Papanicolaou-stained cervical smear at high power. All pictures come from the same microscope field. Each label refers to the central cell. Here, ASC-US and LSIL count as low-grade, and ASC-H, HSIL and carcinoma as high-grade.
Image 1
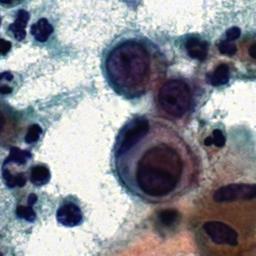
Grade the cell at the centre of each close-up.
Classified as high-grade range, ASC-H to squamous cell carcinoma.
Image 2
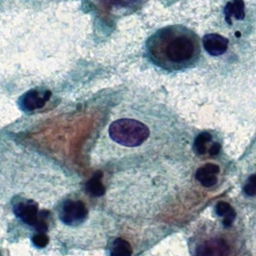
Low-grade range, ASC-US to LSIL.
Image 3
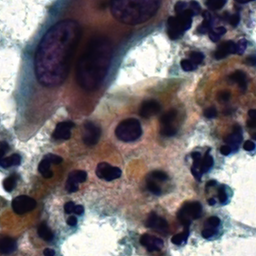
Read as low-grade range, ASC-US to LSIL.
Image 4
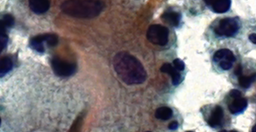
Classified as low-grade range, ASC-US to LSIL.